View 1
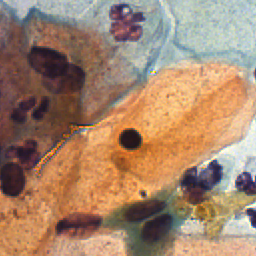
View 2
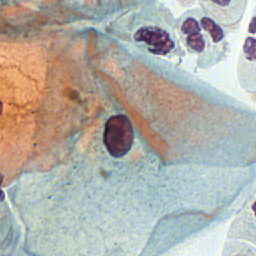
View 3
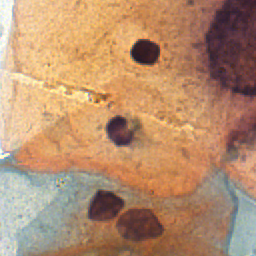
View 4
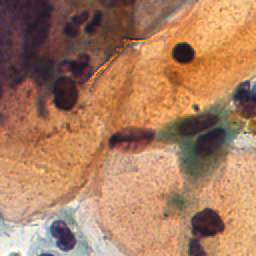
Conventional Pap smear, Papanicolaou stain, 40x objective.
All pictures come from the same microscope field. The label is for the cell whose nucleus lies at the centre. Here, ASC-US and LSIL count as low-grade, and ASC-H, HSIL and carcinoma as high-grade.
View 1: negative (NILM)
View 2: negative (NILM)
View 3: negative (NILM)
View 4: negative (NILM)